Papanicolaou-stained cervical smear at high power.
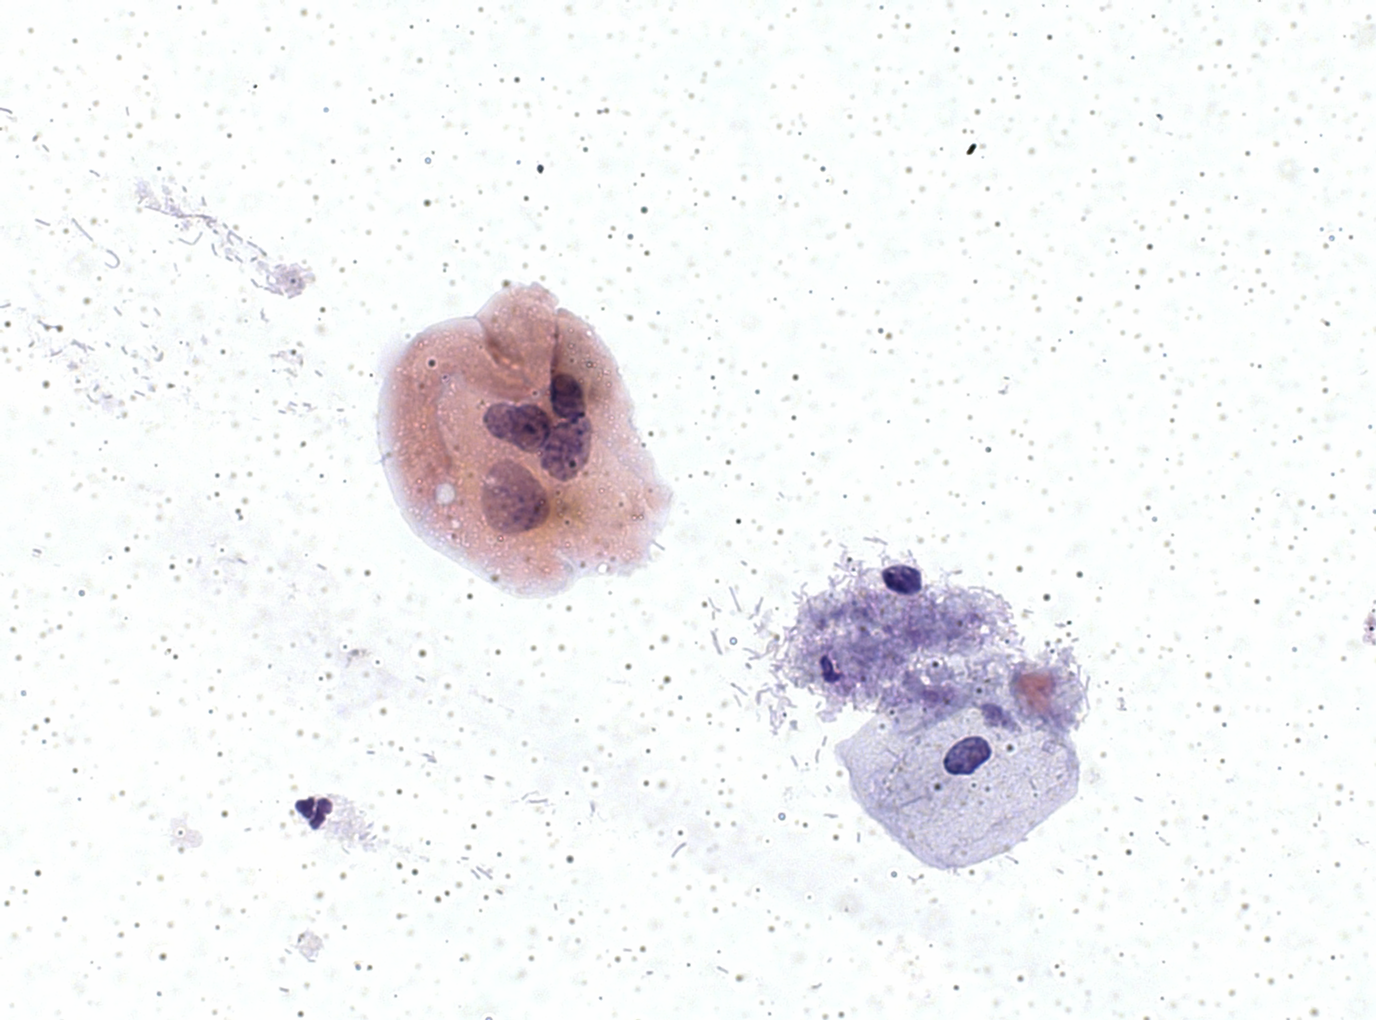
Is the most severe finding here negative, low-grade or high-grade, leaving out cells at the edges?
Low-grade (ASC-US or LSIL).
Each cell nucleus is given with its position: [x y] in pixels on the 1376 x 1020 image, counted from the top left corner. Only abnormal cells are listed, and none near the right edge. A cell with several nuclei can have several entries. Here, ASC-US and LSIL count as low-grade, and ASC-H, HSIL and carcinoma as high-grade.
Atypical or low-grade squamous change (ASC-US or LSIL): [568 401]; [504 418]; [528 425]; [568 445]; [517 497]